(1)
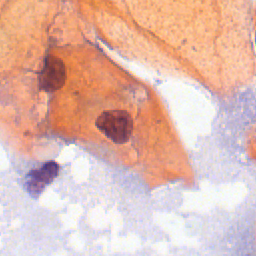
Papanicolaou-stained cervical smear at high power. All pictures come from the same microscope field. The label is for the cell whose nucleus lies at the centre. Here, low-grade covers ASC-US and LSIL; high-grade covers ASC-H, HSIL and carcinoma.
Interpretation: negative (NILM).
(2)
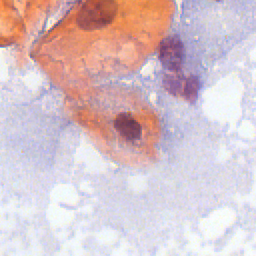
Classified as negative (NILM).
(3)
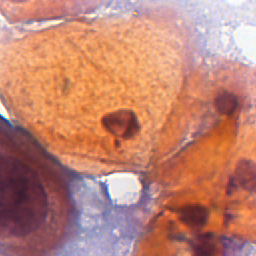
Negative (NILM).
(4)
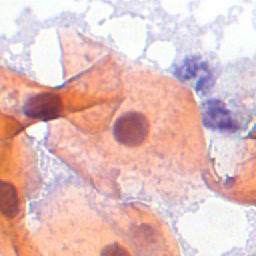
Classified as negative (NILM).
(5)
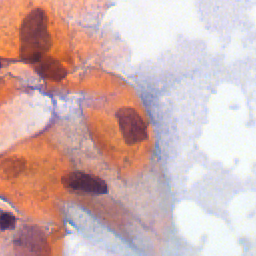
Seen here: negative (NILM).
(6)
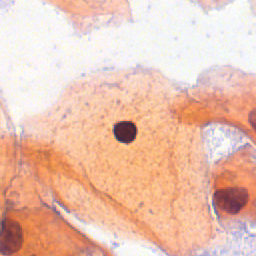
Read as negative (NILM).